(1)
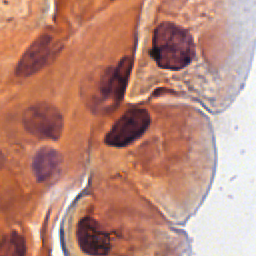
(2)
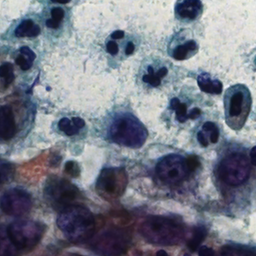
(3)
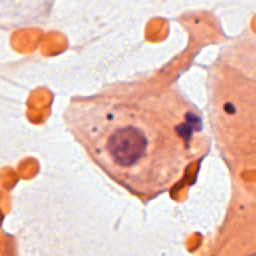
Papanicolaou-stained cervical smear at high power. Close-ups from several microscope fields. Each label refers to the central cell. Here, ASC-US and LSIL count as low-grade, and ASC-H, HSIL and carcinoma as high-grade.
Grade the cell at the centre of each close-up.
Image 1: low-grade (ASC-US or LSIL)
Image 2: high-grade range, ASC-H to squamous cell carcinoma
Image 3: negative for intraepithelial lesion or malignancy (NILM)